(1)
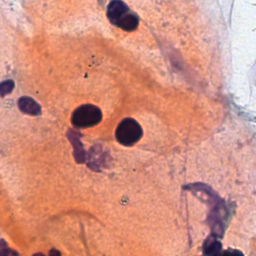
Papanicolaou-stained cervical smear at high power.
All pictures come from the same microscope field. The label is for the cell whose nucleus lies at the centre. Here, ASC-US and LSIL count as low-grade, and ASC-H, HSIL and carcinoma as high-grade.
Grade: negative (NILM)
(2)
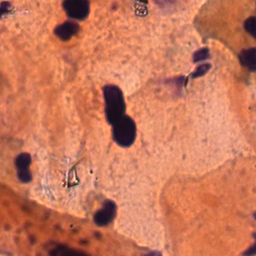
Grade: negative (NILM)